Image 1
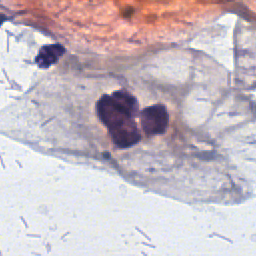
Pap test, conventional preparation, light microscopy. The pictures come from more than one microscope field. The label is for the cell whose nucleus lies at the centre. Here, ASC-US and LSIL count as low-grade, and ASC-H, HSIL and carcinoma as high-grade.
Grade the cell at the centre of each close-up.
Read as negative for intraepithelial lesion or malignancy (NILM).
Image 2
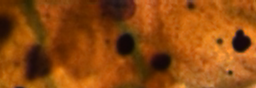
Seen here: negative for intraepithelial lesion or malignancy (NILM).
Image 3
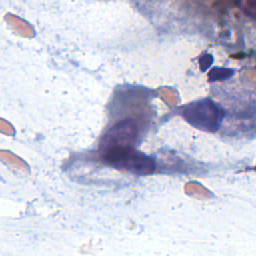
Negative for intraepithelial lesion or malignancy (NILM).
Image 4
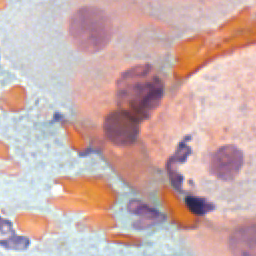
Interpretation: negative for intraepithelial lesion or malignancy (NILM).